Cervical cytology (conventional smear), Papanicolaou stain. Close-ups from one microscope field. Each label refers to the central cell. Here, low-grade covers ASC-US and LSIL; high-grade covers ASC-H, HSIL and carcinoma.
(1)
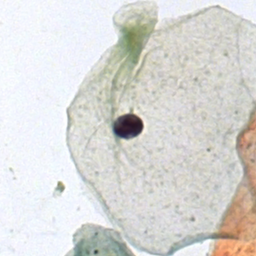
Seen here: negative for intraepithelial lesion or malignancy (NILM).
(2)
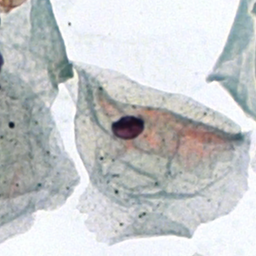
Interpretation: negative for intraepithelial lesion or malignancy (NILM).
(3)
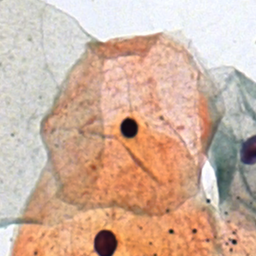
Interpretation: negative for intraepithelial lesion or malignancy (NILM).
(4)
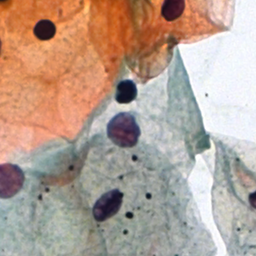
Negative for intraepithelial lesion or malignancy (NILM).